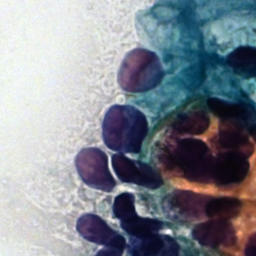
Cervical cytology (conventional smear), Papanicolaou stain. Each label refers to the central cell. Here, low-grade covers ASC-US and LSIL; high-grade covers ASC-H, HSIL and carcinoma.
Seen here: high-grade squamous abnormality (ASC-H, HSIL or carcinoma).